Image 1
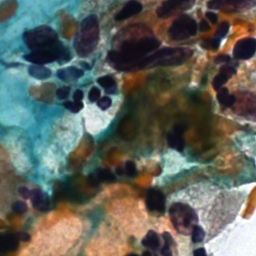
Cervical cytology (conventional smear), Papanicolaou stain.
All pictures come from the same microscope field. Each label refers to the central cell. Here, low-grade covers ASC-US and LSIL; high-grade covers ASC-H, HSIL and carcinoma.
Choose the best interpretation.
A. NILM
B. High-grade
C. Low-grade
A. NILM
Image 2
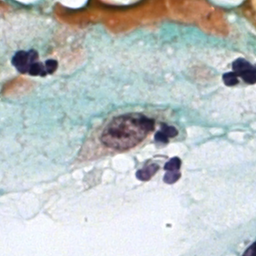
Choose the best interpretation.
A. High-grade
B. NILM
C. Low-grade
A. High-grade
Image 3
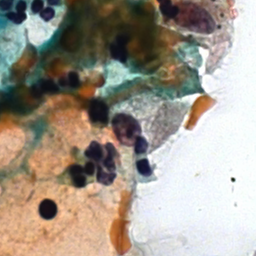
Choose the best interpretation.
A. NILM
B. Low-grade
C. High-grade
A. NILM